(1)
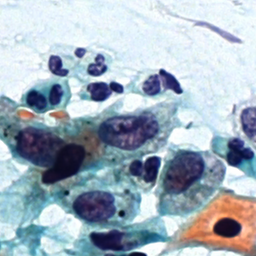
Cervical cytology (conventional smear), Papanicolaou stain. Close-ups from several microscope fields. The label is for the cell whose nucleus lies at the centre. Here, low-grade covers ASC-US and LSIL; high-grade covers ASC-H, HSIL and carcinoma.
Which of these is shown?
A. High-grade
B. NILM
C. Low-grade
A. High-grade
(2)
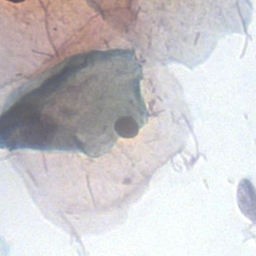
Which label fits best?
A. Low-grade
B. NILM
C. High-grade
B. NILM
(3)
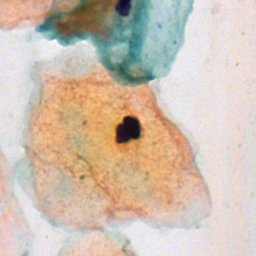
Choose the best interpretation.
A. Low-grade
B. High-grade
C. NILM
C. NILM